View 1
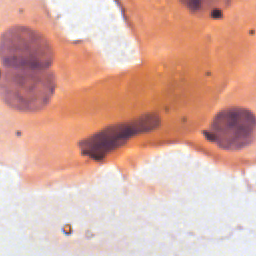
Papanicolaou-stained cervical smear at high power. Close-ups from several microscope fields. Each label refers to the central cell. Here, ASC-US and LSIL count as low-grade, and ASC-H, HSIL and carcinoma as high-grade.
Grade: low-grade
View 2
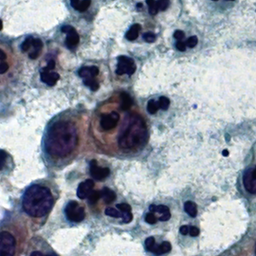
Grade: high-grade
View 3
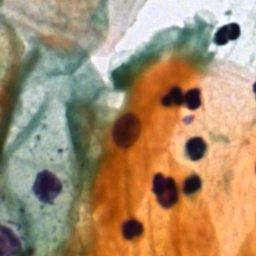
Grade: negative for intraepithelial lesion or malignancy (NILM)
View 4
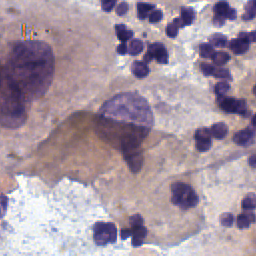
Grade: low-grade
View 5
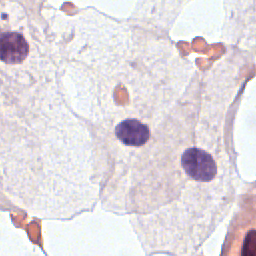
Grade: negative for intraepithelial lesion or malignancy (NILM)